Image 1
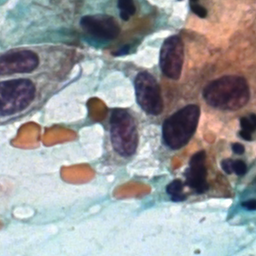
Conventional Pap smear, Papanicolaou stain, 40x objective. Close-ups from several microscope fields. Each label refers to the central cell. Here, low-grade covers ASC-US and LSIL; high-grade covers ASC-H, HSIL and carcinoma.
Grade: high-grade (ASC-H or worse)
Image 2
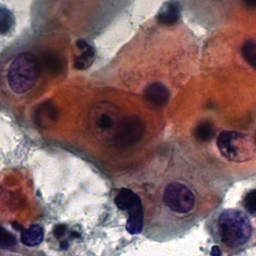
Grade: high-grade (ASC-H or worse)
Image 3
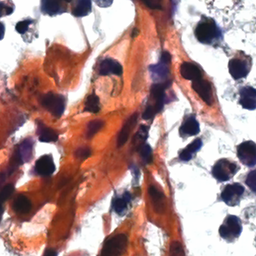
Grade: high-grade (ASC-H or worse)
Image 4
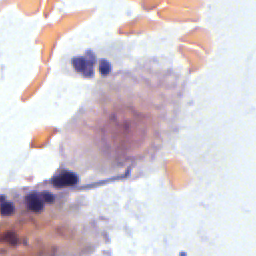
Grade: low-grade (ASC-US or LSIL)